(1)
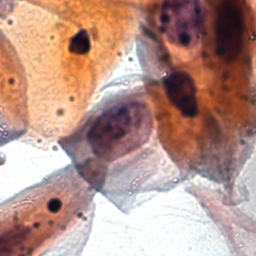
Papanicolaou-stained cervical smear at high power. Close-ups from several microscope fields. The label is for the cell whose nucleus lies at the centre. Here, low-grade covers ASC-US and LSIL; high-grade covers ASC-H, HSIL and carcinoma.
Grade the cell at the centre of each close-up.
Classified as atypical or low-grade squamous change (ASC-US or LSIL).
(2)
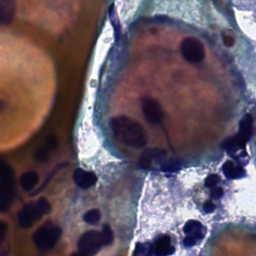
Seen here: NILM.
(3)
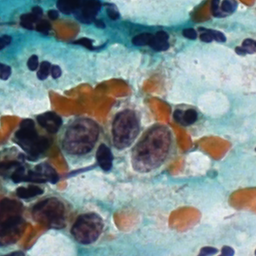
Read as high-grade.
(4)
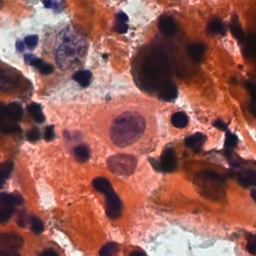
NILM.